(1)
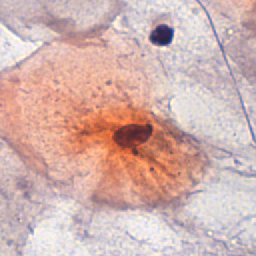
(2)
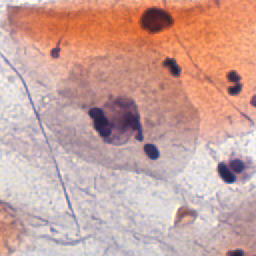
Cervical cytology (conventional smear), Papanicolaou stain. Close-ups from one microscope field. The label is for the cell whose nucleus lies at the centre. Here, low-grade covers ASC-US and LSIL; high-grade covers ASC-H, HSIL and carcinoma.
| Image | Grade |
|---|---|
| 1 | negative (NILM) |
| 2 | negative (NILM) |